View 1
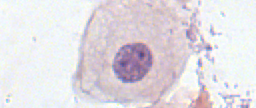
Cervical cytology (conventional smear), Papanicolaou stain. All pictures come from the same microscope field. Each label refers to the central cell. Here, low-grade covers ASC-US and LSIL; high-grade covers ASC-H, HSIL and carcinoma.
Interpretation: NILM.
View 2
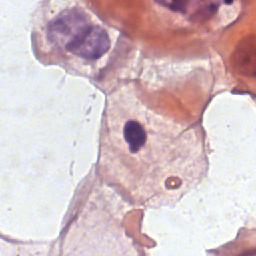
Classified as NILM.
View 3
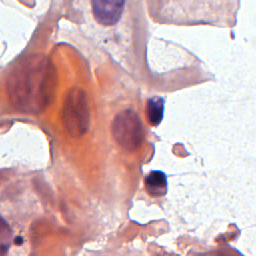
Low-grade.
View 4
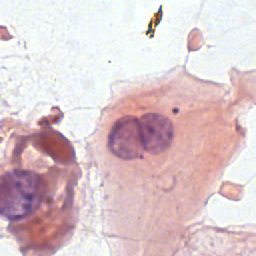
Classified as low-grade.
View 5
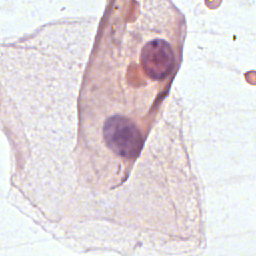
NILM.
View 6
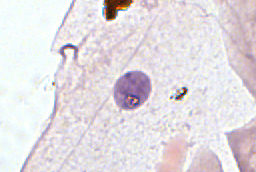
Classified as NILM.
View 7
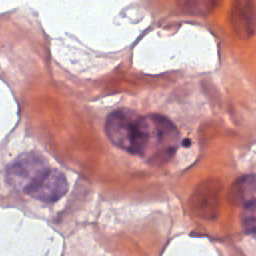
Interpretation: low-grade.
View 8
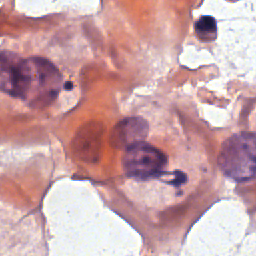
Interpretation: low-grade.